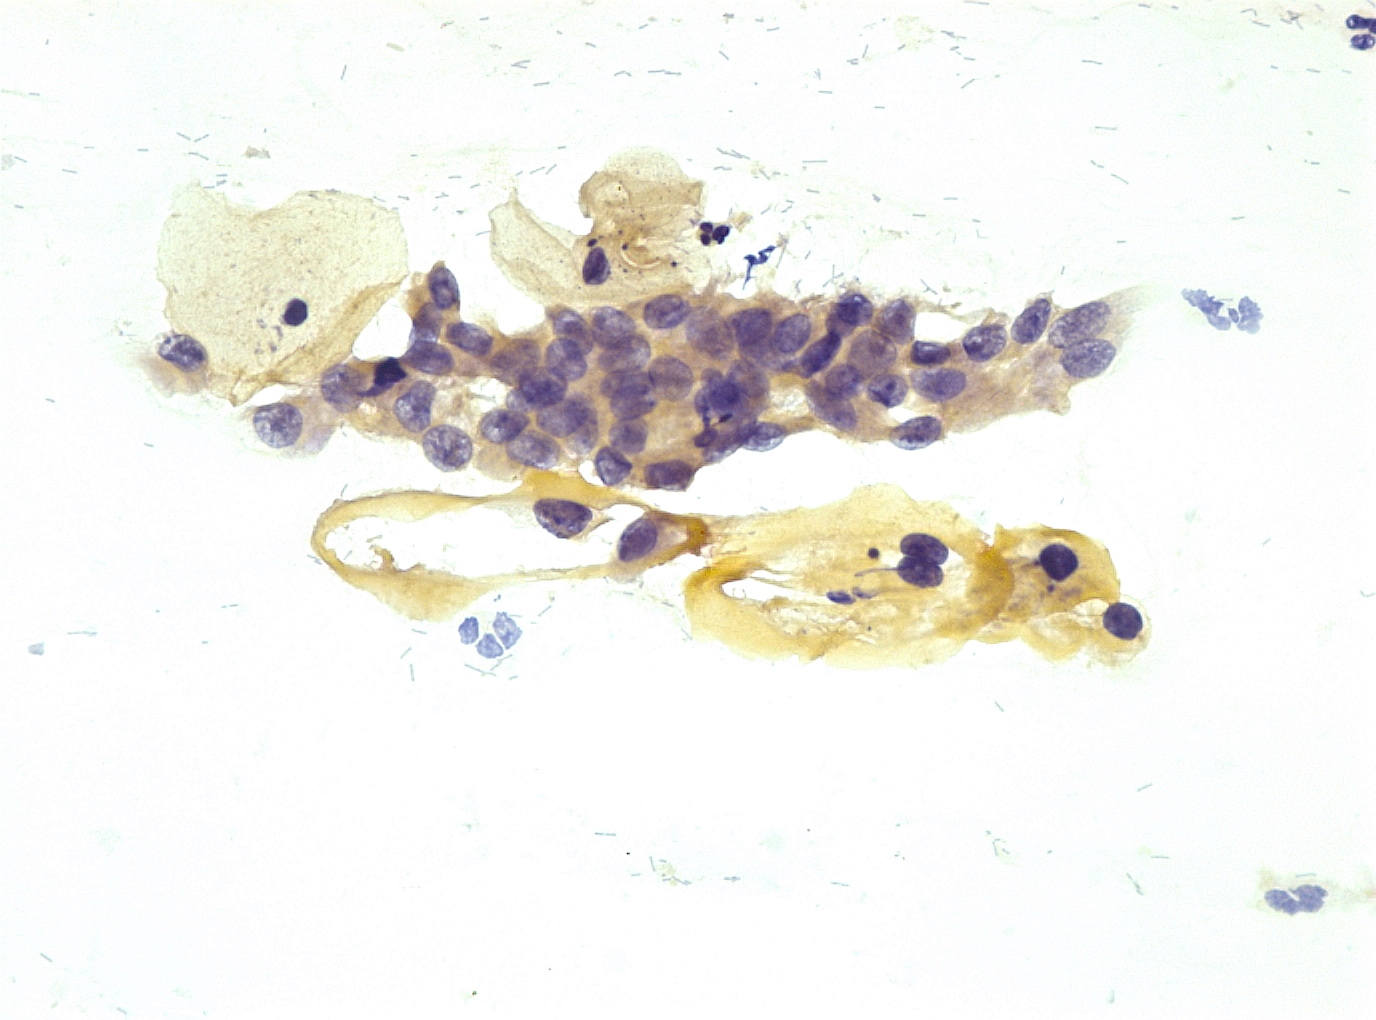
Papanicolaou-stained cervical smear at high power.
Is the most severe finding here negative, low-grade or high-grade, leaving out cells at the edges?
Atypical or low-grade squamous change (ASC-US or LSIL).
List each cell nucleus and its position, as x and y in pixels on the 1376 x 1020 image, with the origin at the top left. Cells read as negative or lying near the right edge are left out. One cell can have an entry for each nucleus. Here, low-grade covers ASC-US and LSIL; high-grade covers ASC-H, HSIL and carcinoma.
Low-grade (ASC-US or LSIL): x=562, y=512; x=638, y=536; x=926, y=545; x=1058, y=556; x=922, y=567; x=1128, y=617